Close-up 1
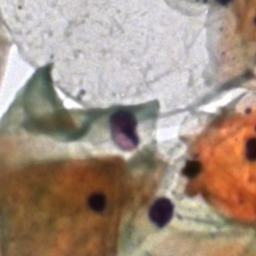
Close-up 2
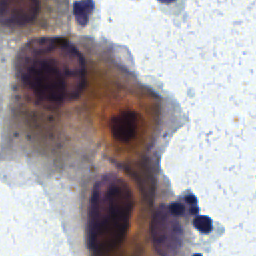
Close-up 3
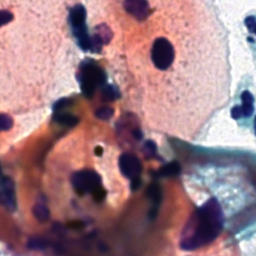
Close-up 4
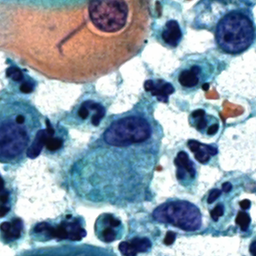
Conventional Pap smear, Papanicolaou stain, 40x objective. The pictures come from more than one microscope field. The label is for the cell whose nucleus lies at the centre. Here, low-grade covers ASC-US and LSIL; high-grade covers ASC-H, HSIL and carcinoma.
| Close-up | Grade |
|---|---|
| 1 | negative (NILM) |
| 2 | low-grade |
| 3 | negative (NILM) |
| 4 | low-grade |